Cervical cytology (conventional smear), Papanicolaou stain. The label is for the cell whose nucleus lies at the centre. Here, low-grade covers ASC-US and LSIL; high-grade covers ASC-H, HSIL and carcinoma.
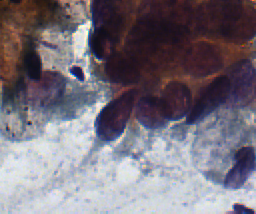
High-grade.